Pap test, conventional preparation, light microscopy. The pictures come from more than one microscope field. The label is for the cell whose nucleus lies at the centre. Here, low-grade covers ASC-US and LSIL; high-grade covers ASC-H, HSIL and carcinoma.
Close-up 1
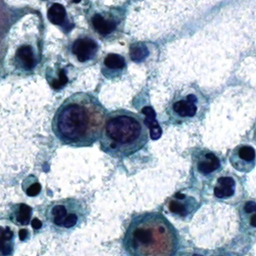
{"grade": "high-grade"}
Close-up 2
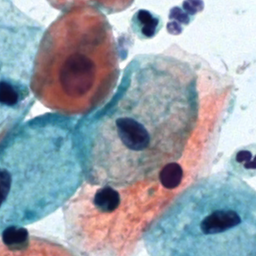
{"grade": "NILM"}
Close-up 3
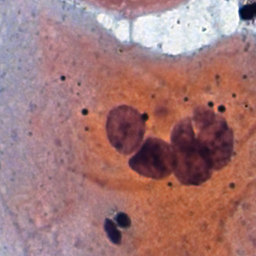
{"grade": "low-grade"}
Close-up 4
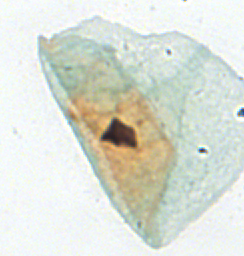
{"grade": "NILM"}